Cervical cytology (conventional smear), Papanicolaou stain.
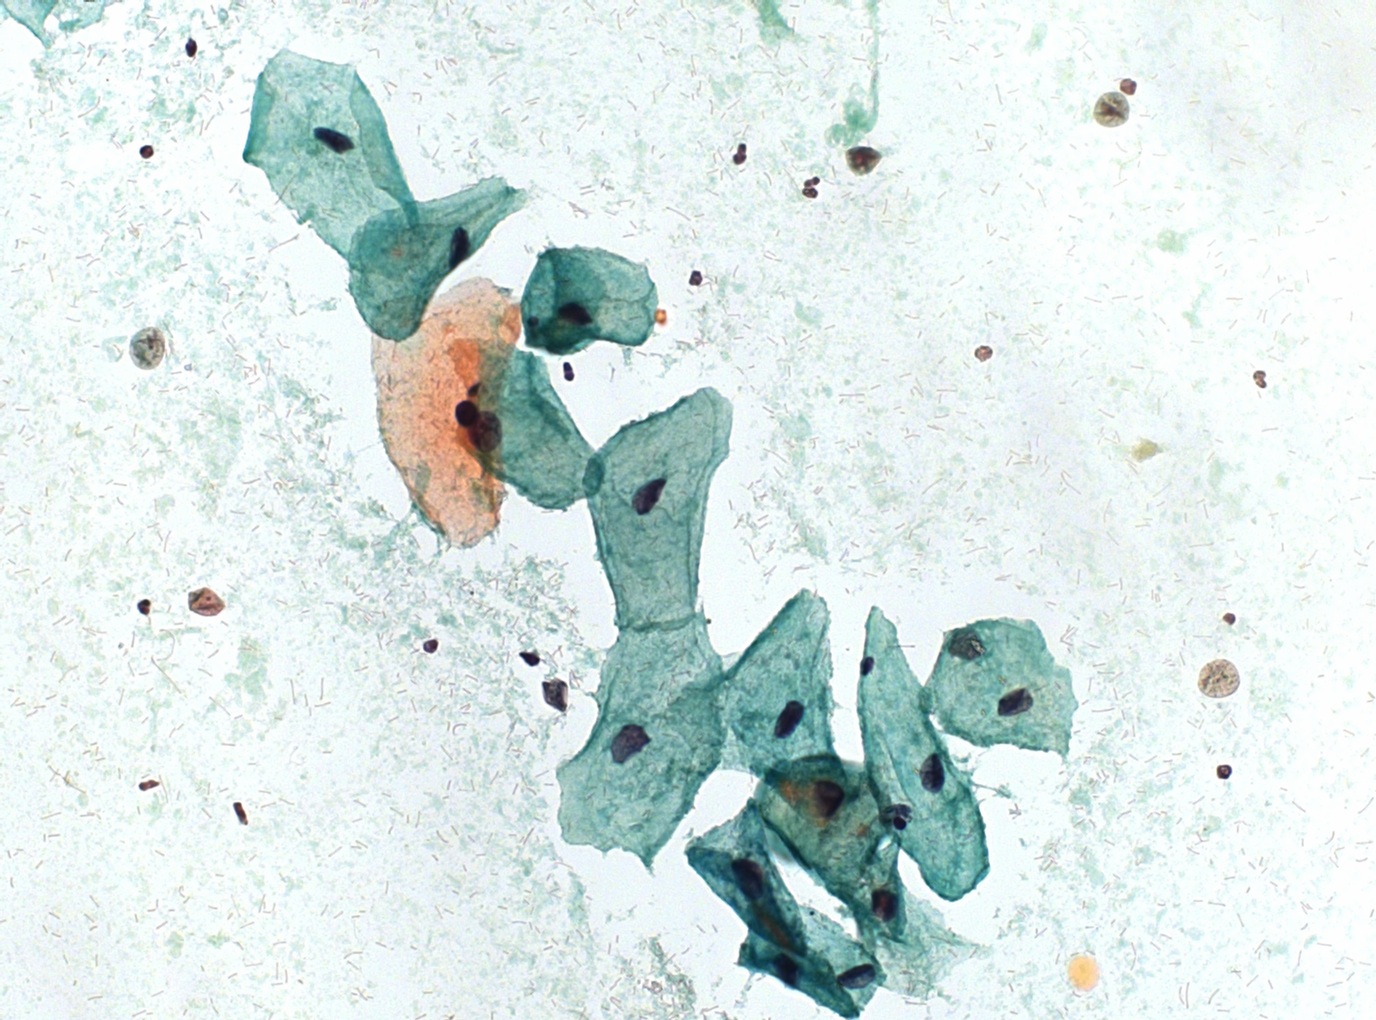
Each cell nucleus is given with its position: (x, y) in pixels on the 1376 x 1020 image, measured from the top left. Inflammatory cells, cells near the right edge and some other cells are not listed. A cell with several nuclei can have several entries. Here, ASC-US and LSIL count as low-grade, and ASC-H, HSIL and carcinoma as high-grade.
NILM at (342, 134)
NILM at (454, 232)
NILM at (575, 317)
NILM at (465, 409)
NILM at (489, 429)
NILM at (652, 488)
NILM at (1013, 700)
NILM at (792, 716)
NILM at (635, 739)
NILM at (929, 762)
NILM at (835, 796)
NILM at (750, 874)
NILM at (887, 905)
NILM at (793, 962)
NILM at (860, 974)
Listed nuclei by grade: 15 NILM.
Highest grade among these cells: negative for intraepithelial lesion or malignancy (NILM).